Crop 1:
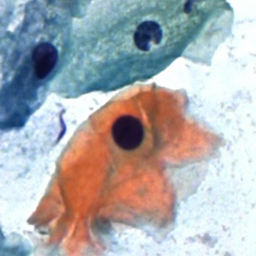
Pap test, conventional preparation, light microscopy.
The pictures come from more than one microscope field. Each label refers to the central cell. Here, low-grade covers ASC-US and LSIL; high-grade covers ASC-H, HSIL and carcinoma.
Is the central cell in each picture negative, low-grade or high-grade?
Negative (NILM).
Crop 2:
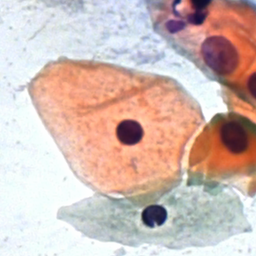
Interpretation: negative (NILM).